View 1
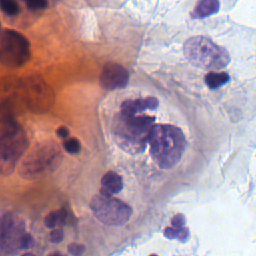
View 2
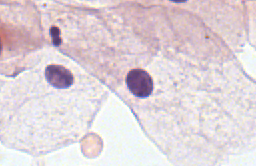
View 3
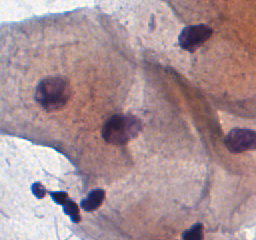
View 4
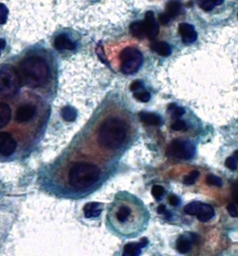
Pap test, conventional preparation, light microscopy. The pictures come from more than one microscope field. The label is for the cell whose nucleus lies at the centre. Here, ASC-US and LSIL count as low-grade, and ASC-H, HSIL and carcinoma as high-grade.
View 1: low-grade (ASC-US or LSIL)
View 2: negative for intraepithelial lesion or malignancy (NILM)
View 3: negative for intraepithelial lesion or malignancy (NILM)
View 4: high-grade range, ASC-H to squamous cell carcinoma